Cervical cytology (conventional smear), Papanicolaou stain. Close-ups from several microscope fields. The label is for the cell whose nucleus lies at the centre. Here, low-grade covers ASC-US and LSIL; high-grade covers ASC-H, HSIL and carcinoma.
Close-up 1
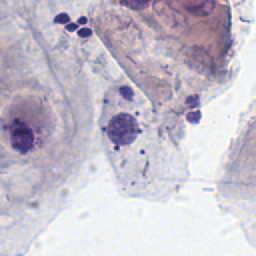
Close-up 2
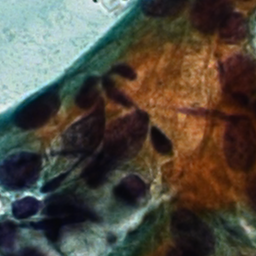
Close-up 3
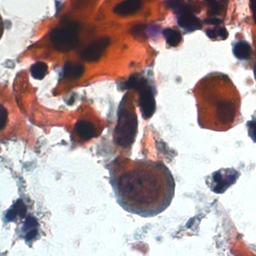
Close-up 1: negative for intraepithelial lesion or malignancy (NILM)
Close-up 2: high-grade squamous abnormality (ASC-H, HSIL or carcinoma)
Close-up 3: high-grade squamous abnormality (ASC-H, HSIL or carcinoma)